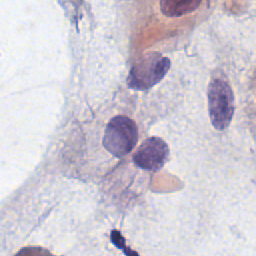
Cervical cytology (conventional smear), Papanicolaou stain.
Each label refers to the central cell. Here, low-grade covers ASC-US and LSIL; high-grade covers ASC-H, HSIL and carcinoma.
Grade: negative for intraepithelial lesion or malignancy (NILM)